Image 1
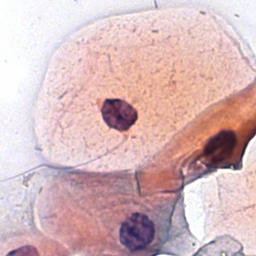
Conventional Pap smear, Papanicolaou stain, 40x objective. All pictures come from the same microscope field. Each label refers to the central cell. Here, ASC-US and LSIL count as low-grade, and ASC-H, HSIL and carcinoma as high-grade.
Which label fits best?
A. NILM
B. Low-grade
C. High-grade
A. NILM
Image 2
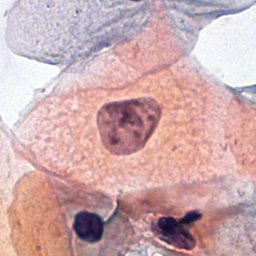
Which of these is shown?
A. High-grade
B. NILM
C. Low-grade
C. Low-grade